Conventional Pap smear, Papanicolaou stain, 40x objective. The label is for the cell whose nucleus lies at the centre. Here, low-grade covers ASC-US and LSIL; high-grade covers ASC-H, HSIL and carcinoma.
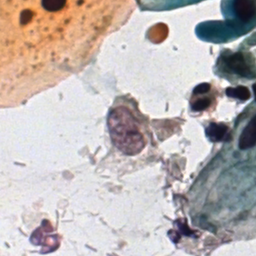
High-grade (ASC-H or worse).